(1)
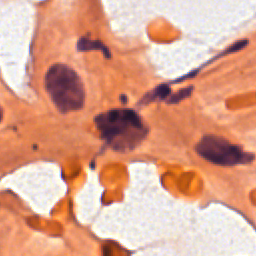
Papanicolaou-stained cervical smear at high power.
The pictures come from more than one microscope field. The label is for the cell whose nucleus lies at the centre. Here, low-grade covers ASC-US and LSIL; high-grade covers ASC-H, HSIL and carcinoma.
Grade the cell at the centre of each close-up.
Seen here: low-grade (ASC-US or LSIL).
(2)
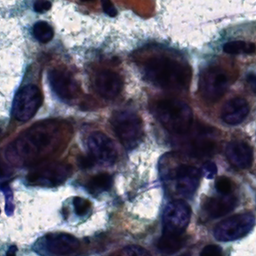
Interpretation: high-grade squamous abnormality (ASC-H, HSIL or carcinoma).
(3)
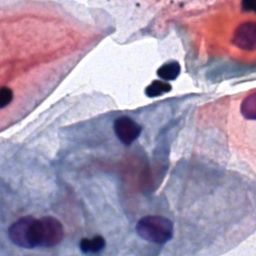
Classified as NILM.